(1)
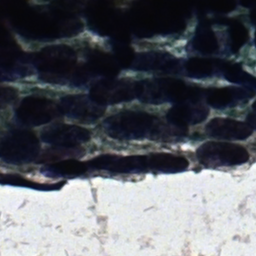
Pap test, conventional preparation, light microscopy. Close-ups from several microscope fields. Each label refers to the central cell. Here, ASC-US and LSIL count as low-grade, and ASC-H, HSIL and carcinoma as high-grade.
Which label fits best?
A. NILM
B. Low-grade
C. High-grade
C. High-grade
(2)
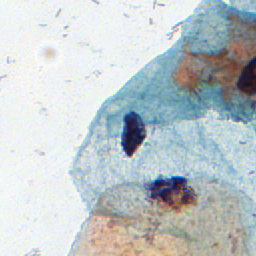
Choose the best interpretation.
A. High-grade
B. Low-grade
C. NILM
C. NILM
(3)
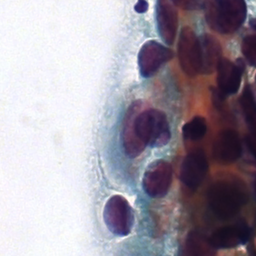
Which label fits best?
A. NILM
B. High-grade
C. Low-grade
B. High-grade